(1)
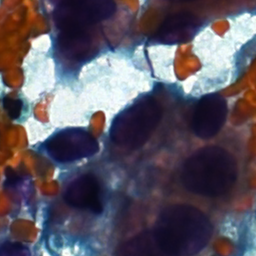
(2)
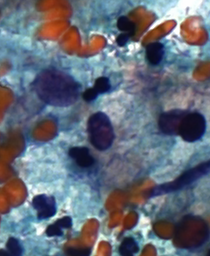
Cervical cytology (conventional smear), Papanicolaou stain.
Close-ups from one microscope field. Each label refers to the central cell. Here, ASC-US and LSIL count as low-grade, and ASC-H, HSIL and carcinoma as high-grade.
Image 1: high-grade squamous abnormality (ASC-H, HSIL or carcinoma)
Image 2: negative (NILM)